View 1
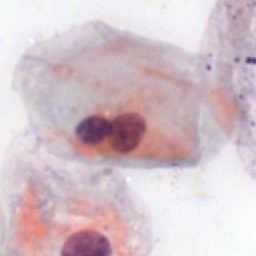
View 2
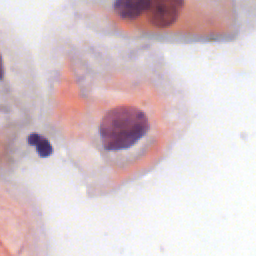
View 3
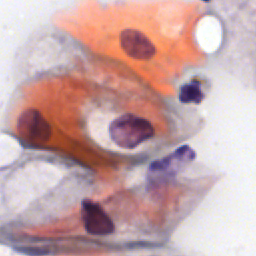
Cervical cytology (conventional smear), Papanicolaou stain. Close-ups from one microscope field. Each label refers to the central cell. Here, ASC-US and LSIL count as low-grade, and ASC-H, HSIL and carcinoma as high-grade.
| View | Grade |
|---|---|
| 1 | NILM |
| 2 | low-grade (ASC-US or LSIL) |
| 3 | low-grade (ASC-US or LSIL) |